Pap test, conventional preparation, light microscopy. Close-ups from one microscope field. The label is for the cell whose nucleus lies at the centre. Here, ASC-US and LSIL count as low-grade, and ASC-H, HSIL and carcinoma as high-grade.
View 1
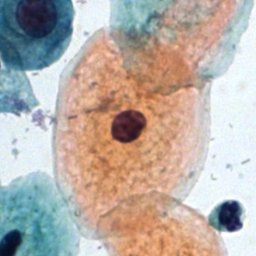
Grade: NILM
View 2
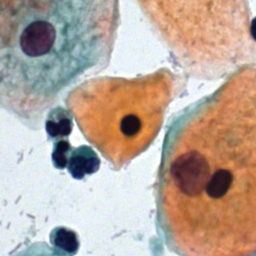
Grade: NILM
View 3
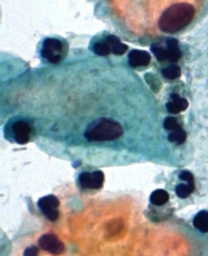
Grade: NILM
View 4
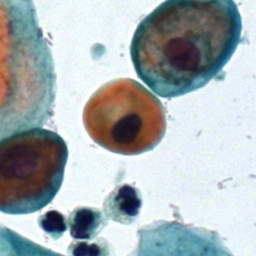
Grade: NILM
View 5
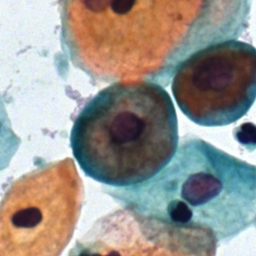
Grade: NILM
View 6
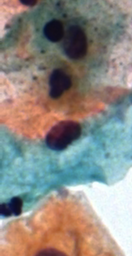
Grade: NILM
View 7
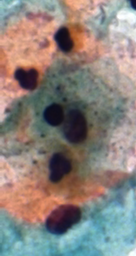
Grade: NILM
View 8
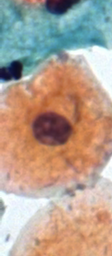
Grade: NILM